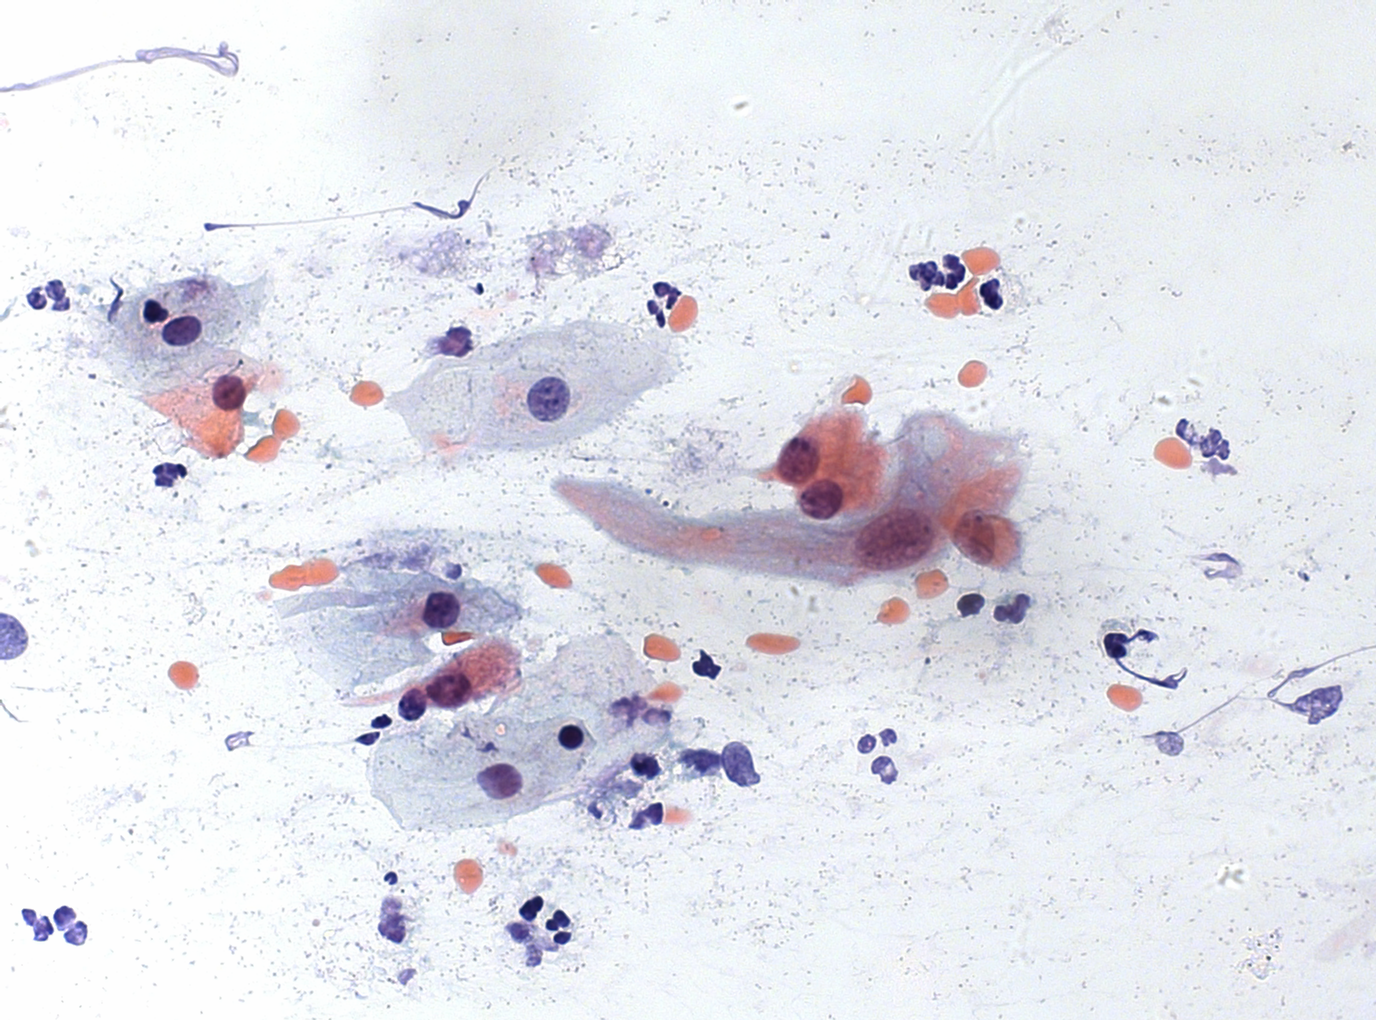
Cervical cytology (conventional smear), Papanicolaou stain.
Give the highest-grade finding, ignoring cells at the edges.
Atypical or low-grade squamous change (ASC-US or LSIL).
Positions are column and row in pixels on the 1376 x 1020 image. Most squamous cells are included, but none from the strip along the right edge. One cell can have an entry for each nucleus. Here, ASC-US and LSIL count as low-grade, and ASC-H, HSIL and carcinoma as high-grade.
NILM at column 184, row 325
NILM at column 228, row 391
NILM at column 545, row 397
NILM at column 794, row 455
NILM at column 827, row 500
NILM at column 978, row 537
Low-grade at column 895, row 538
NILM at column 440, row 607
NILM at column 453, row 688
NILM at column 572, row 735
NILM at column 507, row 781
Listed nuclei by grade: 10 NILM and 1 low-grade.